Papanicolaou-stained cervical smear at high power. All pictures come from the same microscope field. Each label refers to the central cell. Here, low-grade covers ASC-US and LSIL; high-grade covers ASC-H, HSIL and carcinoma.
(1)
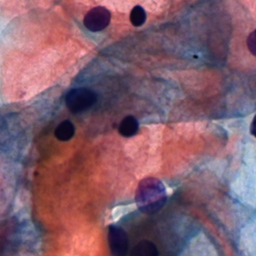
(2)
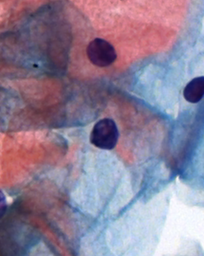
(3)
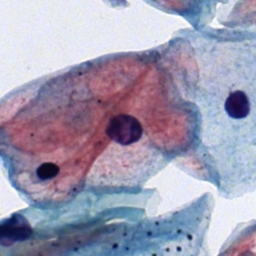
Image 1: negative for intraepithelial lesion or malignancy (NILM)
Image 2: negative for intraepithelial lesion or malignancy (NILM)
Image 3: negative for intraepithelial lesion or malignancy (NILM)